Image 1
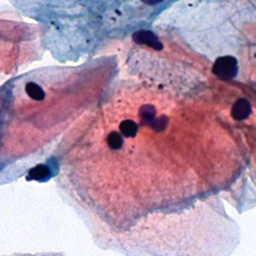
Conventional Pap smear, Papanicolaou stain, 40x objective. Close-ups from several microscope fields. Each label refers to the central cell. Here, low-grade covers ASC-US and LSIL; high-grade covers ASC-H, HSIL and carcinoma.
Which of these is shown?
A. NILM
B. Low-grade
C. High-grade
A. NILM
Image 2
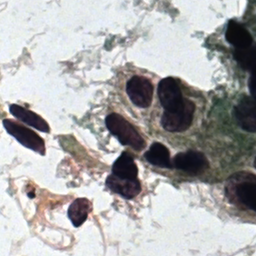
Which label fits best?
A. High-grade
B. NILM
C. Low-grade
A. High-grade
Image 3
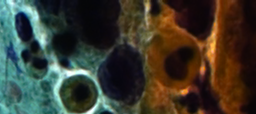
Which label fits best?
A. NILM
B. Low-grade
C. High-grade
C. High-grade